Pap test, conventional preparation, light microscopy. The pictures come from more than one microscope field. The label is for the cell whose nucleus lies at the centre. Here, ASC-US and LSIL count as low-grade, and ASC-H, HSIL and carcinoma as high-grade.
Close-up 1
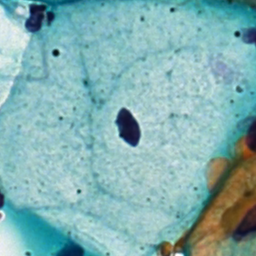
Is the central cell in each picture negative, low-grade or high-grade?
Seen here: negative (NILM).
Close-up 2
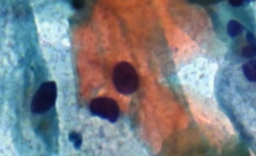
Interpretation: negative (NILM).
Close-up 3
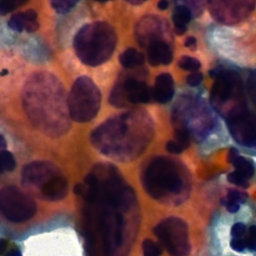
Interpretation: high-grade range, ASC-H to squamous cell carcinoma.